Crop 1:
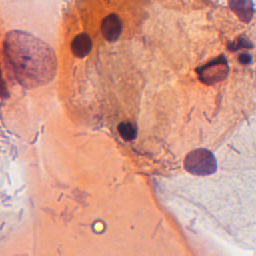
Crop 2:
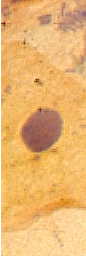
Pap test, conventional preparation, light microscopy.
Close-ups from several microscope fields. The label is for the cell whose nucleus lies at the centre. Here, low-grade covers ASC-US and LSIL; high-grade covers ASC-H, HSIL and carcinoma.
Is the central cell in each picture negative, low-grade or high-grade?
Crop 1: negative (NILM)
Crop 2: negative (NILM)